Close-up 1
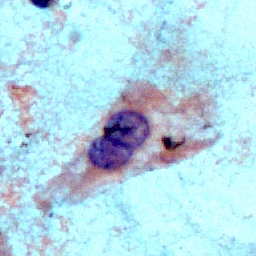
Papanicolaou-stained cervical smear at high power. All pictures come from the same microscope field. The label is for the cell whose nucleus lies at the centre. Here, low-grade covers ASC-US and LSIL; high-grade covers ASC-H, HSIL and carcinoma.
Read as low-grade range, ASC-US to LSIL.
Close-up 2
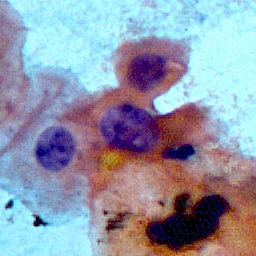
Classified as low-grade range, ASC-US to LSIL.
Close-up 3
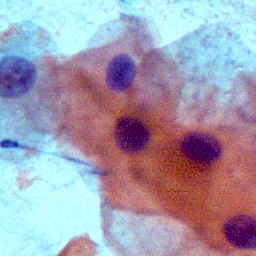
Seen here: NILM.